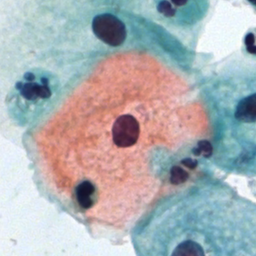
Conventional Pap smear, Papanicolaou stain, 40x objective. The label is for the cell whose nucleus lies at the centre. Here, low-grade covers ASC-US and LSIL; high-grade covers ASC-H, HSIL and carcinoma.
Grade: negative for intraepithelial lesion or malignancy (NILM)